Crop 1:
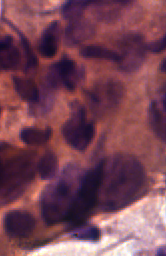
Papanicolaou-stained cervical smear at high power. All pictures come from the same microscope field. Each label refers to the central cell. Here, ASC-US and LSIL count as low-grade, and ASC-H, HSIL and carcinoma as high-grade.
{"grade": "low-grade"}
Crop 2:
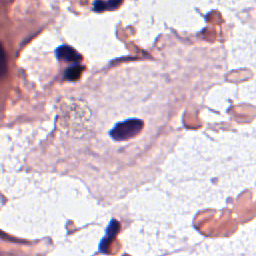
{"grade": "NILM"}
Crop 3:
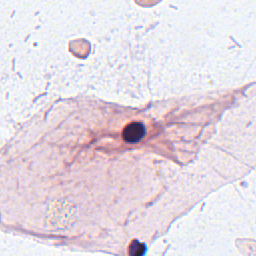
{"grade": "NILM"}
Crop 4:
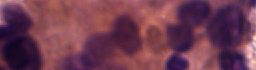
{"grade": "low-grade"}